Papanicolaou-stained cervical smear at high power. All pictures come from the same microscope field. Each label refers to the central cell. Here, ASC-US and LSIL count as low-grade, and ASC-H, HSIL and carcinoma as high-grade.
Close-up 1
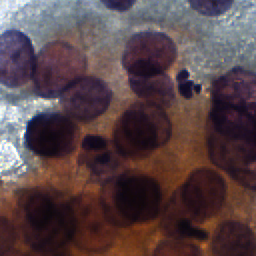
Grade: high-grade (ASC-H or worse)
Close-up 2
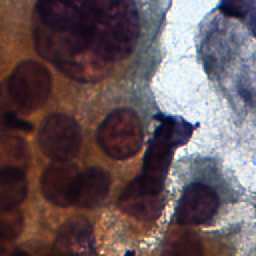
Grade: high-grade (ASC-H or worse)
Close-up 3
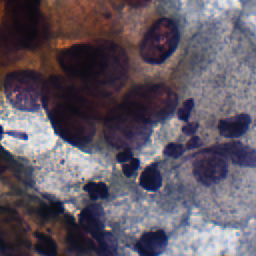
Grade: high-grade (ASC-H or worse)
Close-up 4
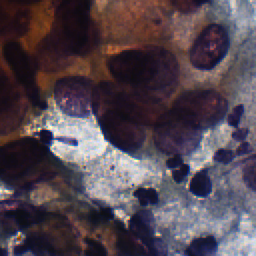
Grade: high-grade (ASC-H or worse)
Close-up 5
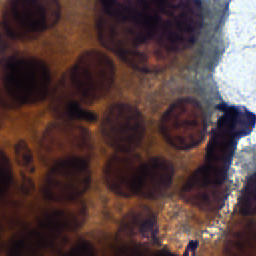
Grade: high-grade (ASC-H or worse)